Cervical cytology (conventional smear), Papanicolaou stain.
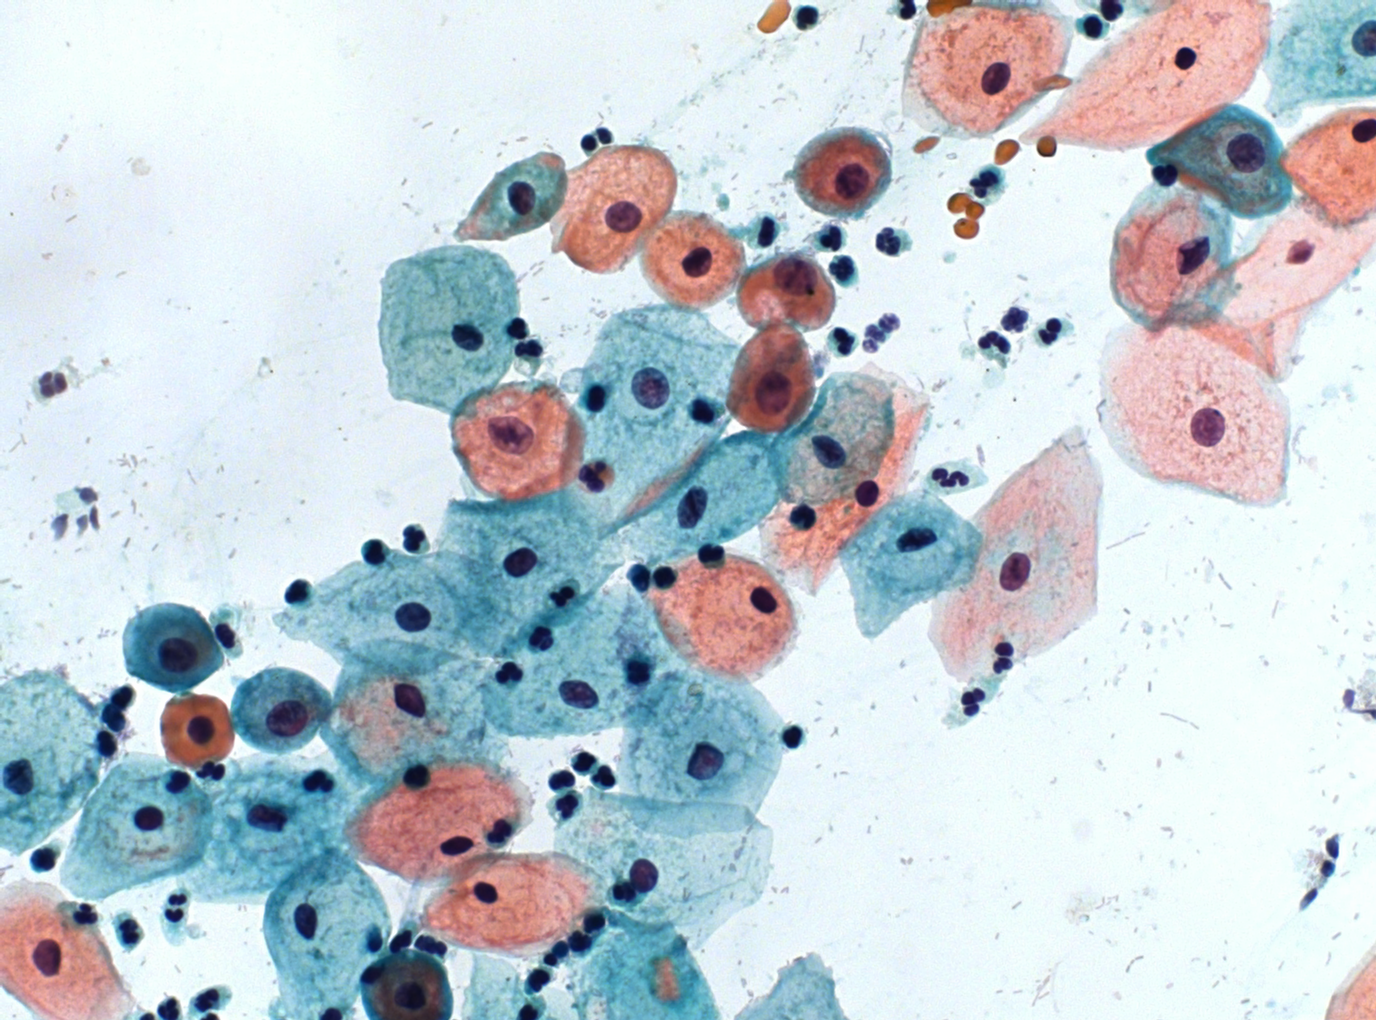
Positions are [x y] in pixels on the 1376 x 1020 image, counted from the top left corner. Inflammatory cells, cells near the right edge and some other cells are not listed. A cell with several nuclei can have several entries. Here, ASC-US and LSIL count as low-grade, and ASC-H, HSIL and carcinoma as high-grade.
NILM: [1180 58]; [992 78]; [1247 149]; [853 181]; [520 196]; [620 216]; [1190 254]; [702 262]; [791 270]; [468 338]; [650 384]; [774 392]; [1210 426]; [506 434]; [824 446]; [870 492]; [692 504]; [912 536]; [516 564]; [1018 566]; [764 604]; [406 616]; [176 656]; [582 688]; [412 708]; [288 712]; [200 728]; [706 754]; [20 777]; [152 812]; [264 818]; [454 844]; [640 870]; [487 890]; [307 919]; [49 956]; [409 996]
Listed nuclei by grade: 37 NILM.
Most severe finding listed: negative (NILM).